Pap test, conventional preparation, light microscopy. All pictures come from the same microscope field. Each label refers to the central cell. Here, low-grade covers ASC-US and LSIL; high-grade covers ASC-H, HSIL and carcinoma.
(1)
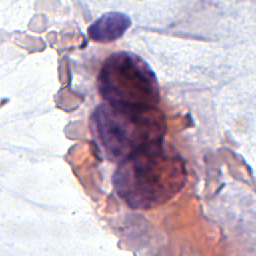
{"grade": "low-grade"}
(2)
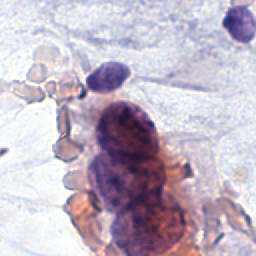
{"grade": "low-grade"}
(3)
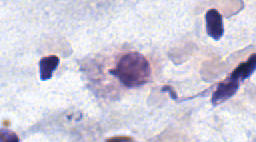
{"grade": "NILM"}